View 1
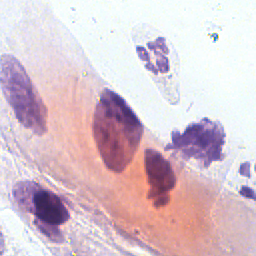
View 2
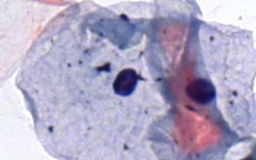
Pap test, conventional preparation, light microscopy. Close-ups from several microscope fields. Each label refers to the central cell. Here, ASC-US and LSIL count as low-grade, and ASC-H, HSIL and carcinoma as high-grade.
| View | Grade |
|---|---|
| 1 | low-grade |
| 2 | negative (NILM) |